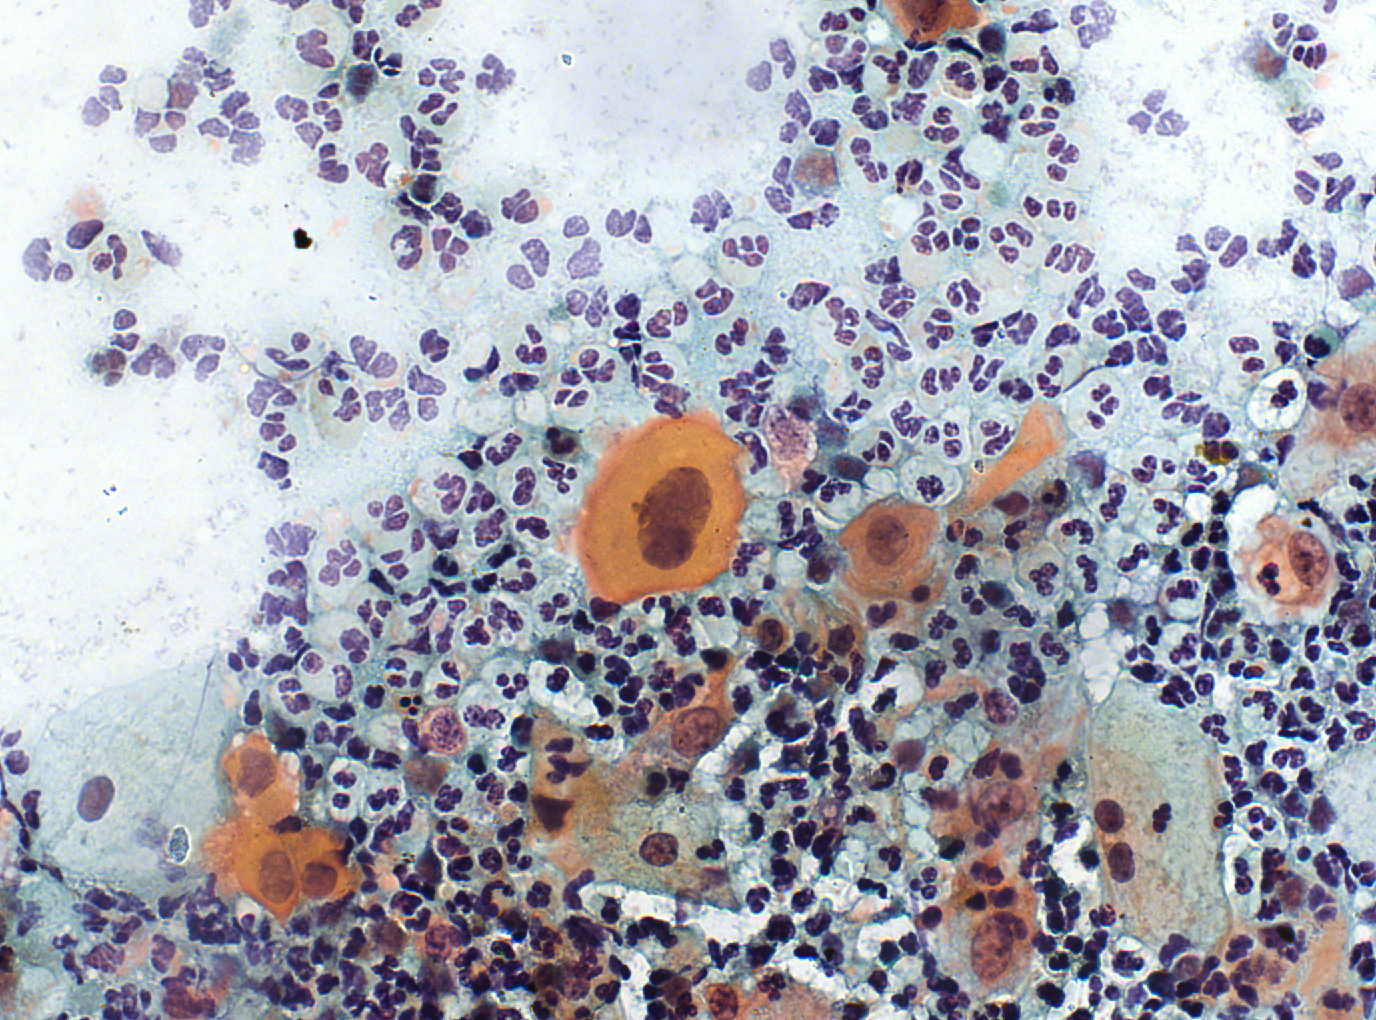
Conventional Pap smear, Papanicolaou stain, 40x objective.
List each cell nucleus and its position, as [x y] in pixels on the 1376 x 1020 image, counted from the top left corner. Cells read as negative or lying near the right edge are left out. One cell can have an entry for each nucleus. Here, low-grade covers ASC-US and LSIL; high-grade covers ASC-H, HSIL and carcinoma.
- [677 516]: low-grade range, ASC-US to LSIL
Most severe finding listed: atypical or low-grade squamous change (ASC-US or LSIL).